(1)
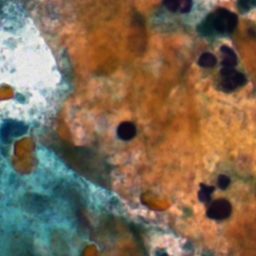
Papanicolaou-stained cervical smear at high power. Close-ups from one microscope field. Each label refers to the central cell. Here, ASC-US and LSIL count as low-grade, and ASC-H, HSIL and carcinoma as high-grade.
Seen here: negative (NILM).
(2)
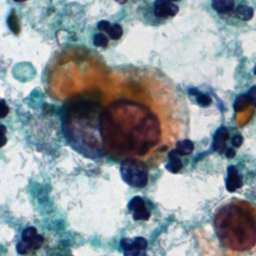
Classified as high-grade.